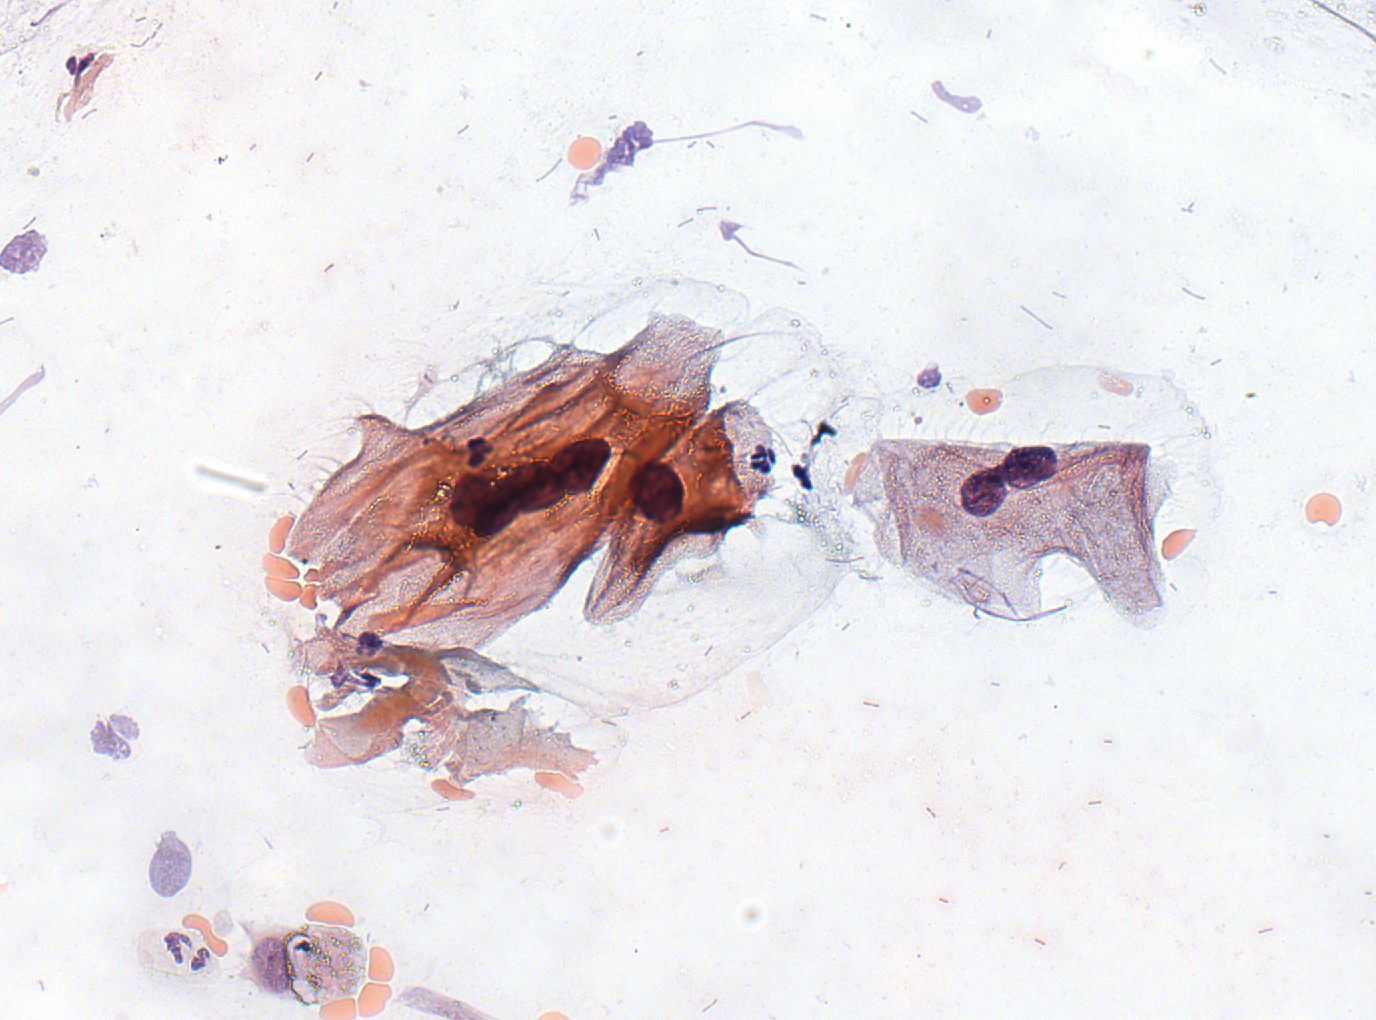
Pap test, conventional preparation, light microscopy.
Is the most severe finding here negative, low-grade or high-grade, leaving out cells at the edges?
Atypical or low-grade squamous change (ASC-US or LSIL).
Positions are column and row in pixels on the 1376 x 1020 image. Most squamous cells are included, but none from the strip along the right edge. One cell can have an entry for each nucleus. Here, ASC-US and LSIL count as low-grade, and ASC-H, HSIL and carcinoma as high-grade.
Low-grade: column 573, row 465; column 1033, row 471; column 665, row 481; column 539, row 489; column 475, row 491; column 993, row 491; column 488, row 502